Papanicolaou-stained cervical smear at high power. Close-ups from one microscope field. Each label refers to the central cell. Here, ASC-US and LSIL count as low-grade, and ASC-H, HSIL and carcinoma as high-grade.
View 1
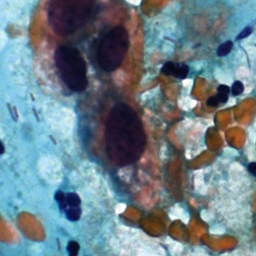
High-grade.
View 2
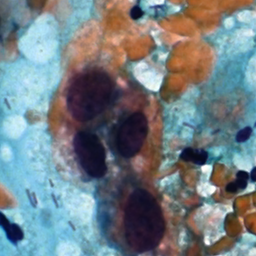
Interpretation: high-grade.